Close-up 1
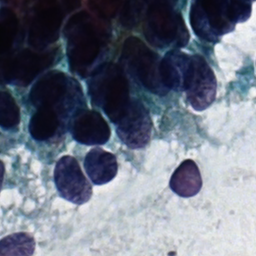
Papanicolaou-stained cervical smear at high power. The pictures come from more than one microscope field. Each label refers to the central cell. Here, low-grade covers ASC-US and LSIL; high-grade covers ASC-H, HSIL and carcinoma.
High-grade range, ASC-H to squamous cell carcinoma.
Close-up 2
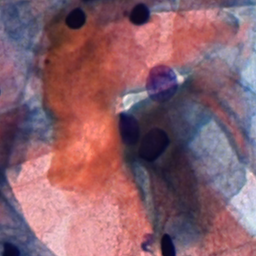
Classified as negative for intraepithelial lesion or malignancy (NILM).
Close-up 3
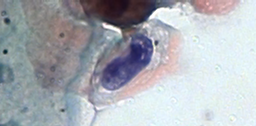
Interpretation: low-grade.
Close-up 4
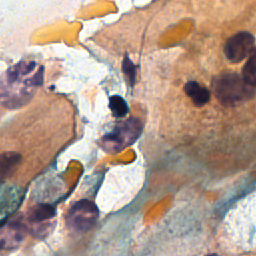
Negative for intraepithelial lesion or malignancy (NILM).
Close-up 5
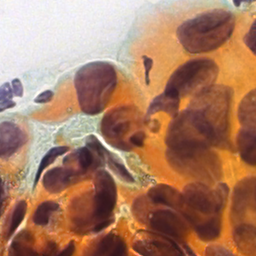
Seen here: high-grade range, ASC-H to squamous cell carcinoma.
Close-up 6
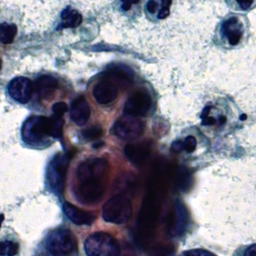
Interpretation: high-grade range, ASC-H to squamous cell carcinoma.
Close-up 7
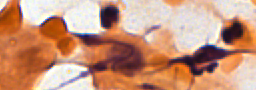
Classified as negative for intraepithelial lesion or malignancy (NILM).
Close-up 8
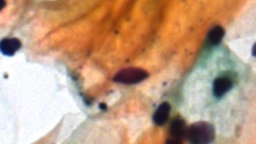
Seen here: negative for intraepithelial lesion or malignancy (NILM).